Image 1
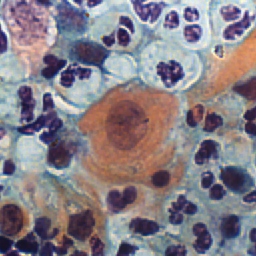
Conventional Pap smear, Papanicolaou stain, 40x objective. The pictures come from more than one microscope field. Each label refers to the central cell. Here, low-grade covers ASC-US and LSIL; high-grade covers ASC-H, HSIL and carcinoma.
{"grade": "NILM"}
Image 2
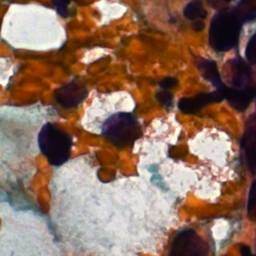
{"grade": "high-grade"}
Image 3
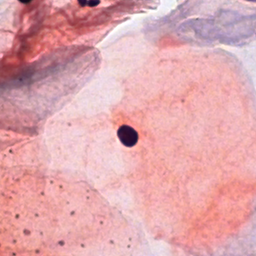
{"grade": "NILM"}
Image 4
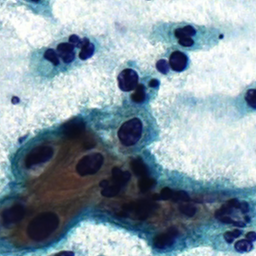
{"grade": "low-grade"}
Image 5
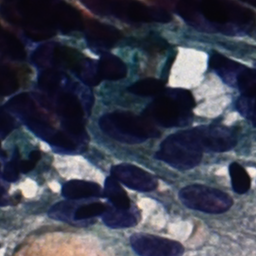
{"grade": "high-grade"}
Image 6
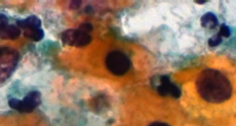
{"grade": "low-grade"}